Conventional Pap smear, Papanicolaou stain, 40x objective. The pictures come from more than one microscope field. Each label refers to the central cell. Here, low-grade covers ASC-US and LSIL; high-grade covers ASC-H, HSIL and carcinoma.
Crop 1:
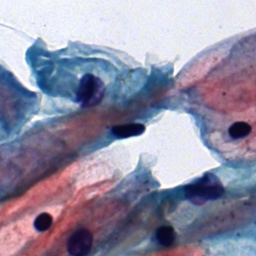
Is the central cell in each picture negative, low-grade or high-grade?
Read as negative (NILM).
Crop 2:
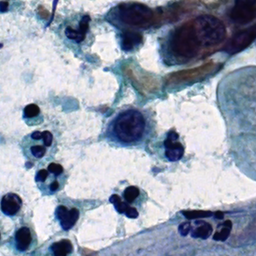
Read as high-grade range, ASC-H to squamous cell carcinoma.
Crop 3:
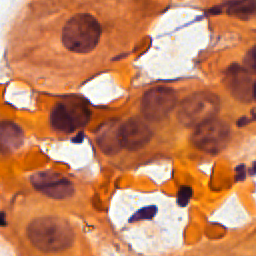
Classified as negative (NILM).
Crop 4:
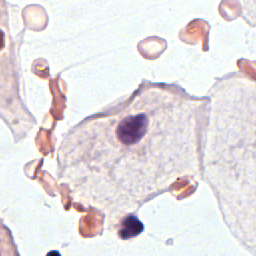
Seen here: negative (NILM).
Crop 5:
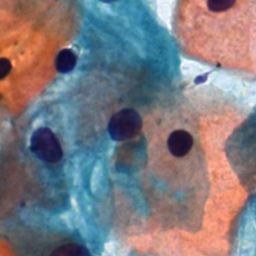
Classified as negative (NILM).
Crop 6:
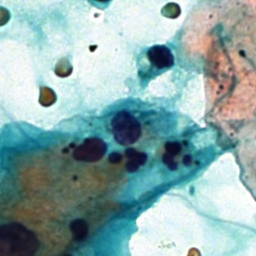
Classified as low-grade.